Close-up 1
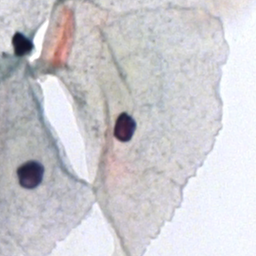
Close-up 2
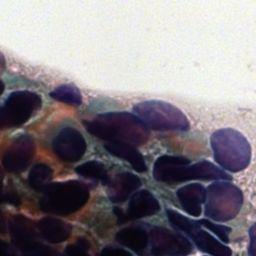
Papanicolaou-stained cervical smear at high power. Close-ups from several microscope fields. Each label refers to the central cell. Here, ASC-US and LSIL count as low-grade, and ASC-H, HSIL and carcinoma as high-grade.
Close-up 1: negative (NILM)
Close-up 2: high-grade range, ASC-H to squamous cell carcinoma